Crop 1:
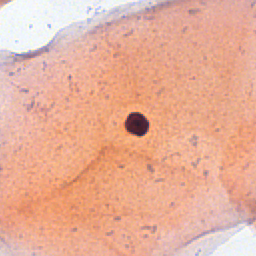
Papanicolaou-stained cervical smear at high power.
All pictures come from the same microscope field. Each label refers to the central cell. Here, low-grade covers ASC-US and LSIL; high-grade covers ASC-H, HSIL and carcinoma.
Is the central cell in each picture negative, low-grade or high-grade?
Classified as NILM.
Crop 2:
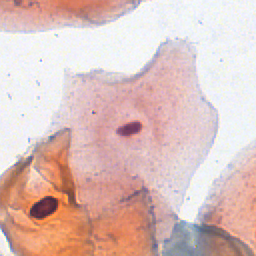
Read as NILM.
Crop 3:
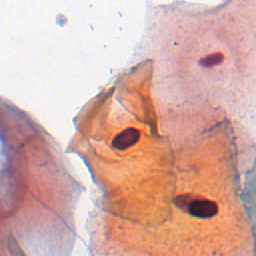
Interpretation: NILM.
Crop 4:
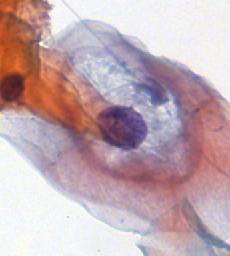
Classified as low-grade range, ASC-US to LSIL.
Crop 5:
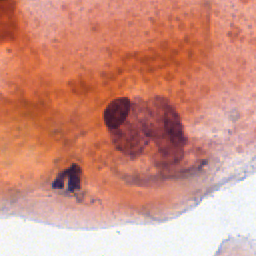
Seen here: low-grade range, ASC-US to LSIL.
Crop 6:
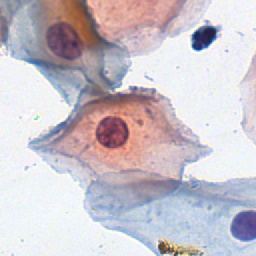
Classified as NILM.
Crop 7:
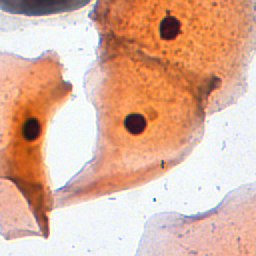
Interpretation: NILM.
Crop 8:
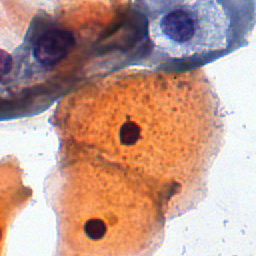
Interpretation: NILM.